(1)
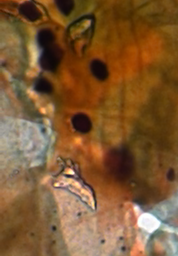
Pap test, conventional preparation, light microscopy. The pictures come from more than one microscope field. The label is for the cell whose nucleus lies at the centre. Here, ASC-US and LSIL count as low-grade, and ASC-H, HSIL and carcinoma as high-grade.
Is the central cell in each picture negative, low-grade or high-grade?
Classified as NILM.
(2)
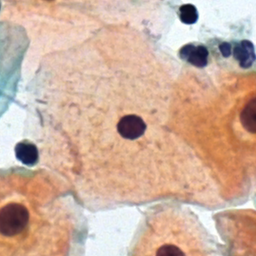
Read as NILM.
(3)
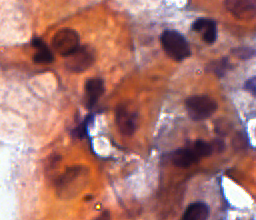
Interpretation: NILM.
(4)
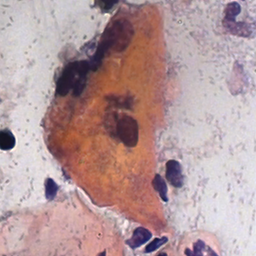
Seen here: NILM.
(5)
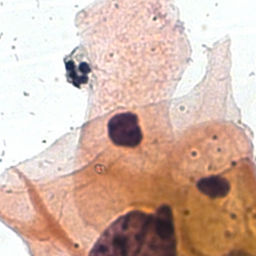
Low-grade.
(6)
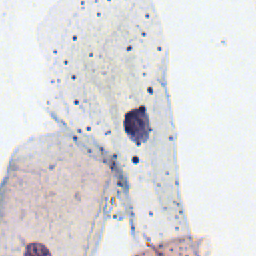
Classified as NILM.
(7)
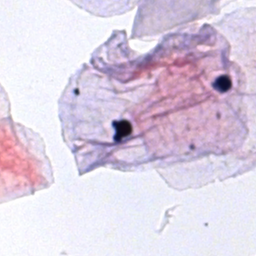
Seen here: NILM.
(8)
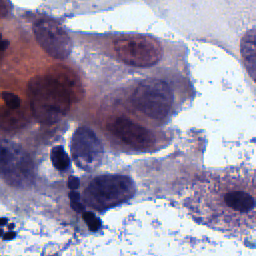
Classified as high-grade range, ASC-H to squamous cell carcinoma.